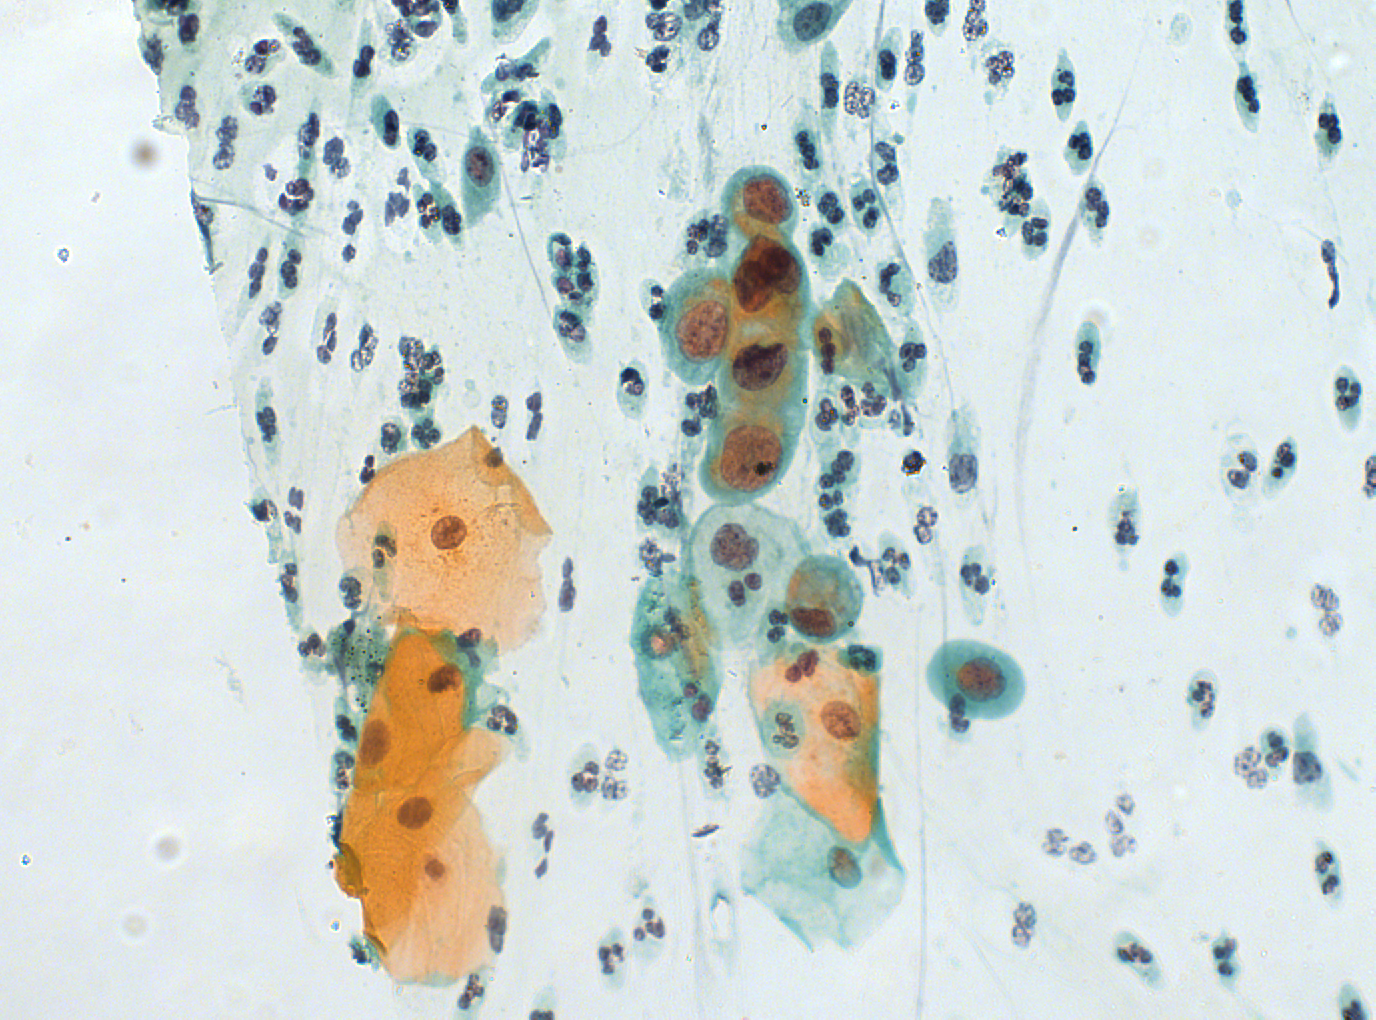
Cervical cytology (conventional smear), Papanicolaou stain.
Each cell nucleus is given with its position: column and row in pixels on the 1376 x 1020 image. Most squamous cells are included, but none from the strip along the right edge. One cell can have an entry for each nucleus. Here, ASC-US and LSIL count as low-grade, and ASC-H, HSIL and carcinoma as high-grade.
1. NILM: column 810, row 24
2. NILM: column 479, row 169
3. High-grade: column 775, row 197
4. High-grade: column 785, row 267
5. High-grade: column 750, row 289
6. High-grade: column 694, row 327
7. High-grade: column 763, row 367
8. High-grade: column 747, row 460
9. NILM: column 450, row 535
10. NILM: column 729, row 542
11. NILM: column 747, row 554
12. NILM: column 815, row 621
13. NILM: column 658, row 639
14. NILM: column 444, row 674
15. High-grade: column 983, row 675
16. NILM: column 843, row 729
17. NILM: column 365, row 741
18. NILM: column 417, row 810
19. NILM: column 839, row 860
Listed nuclei by grade: 12 NILM and 7 high-grade.
Most severe finding listed: high-grade squamous abnormality (ASC-H, HSIL or carcinoma).